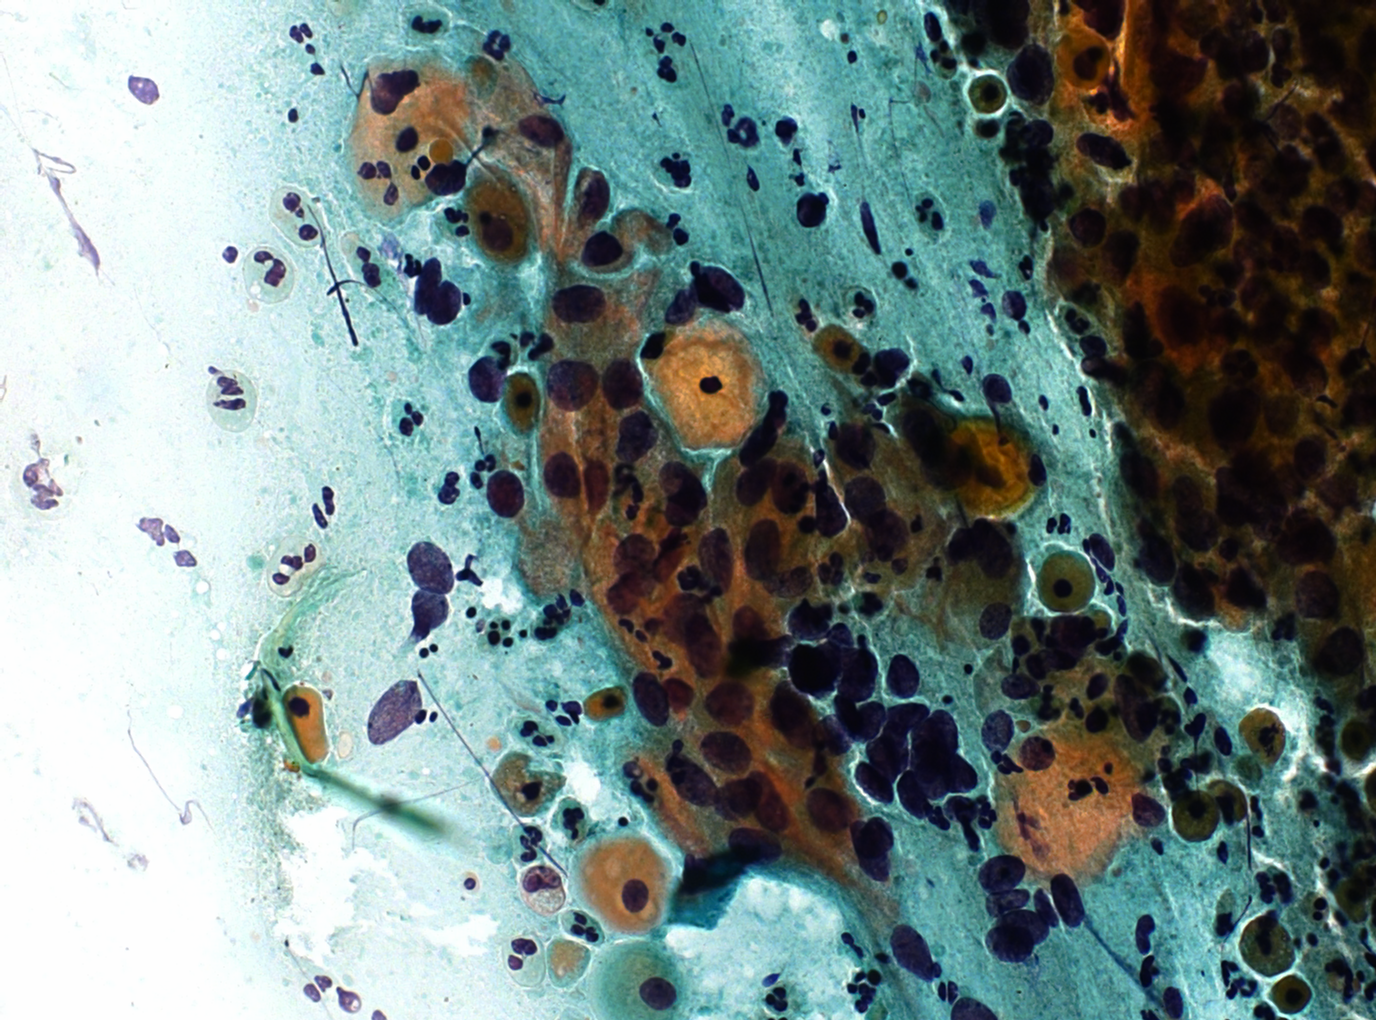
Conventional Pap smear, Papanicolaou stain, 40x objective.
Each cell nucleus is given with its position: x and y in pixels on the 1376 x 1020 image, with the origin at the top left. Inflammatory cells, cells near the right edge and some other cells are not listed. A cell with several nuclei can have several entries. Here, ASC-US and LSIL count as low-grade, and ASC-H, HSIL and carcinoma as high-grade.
- x=1037, y=57: high-grade
- x=1024, y=77: high-grade
- x=1180, y=78: high-grade
- x=542, y=134: NILM
- x=407, y=135: NILM
- x=1106, y=152: high-grade
- x=595, y=202: high-grade
- x=1089, y=228: high-grade
- x=1196, y=232: high-grade
- x=495, y=233: NILM
- x=602, y=245: high-grade
- x=1117, y=256: high-grade
- x=427, y=283: high-grade
- x=721, y=287: high-grade
- x=584, y=301: high-grade
- x=447, y=303: high-grade
- x=623, y=373: high-grade
- x=488, y=375: high-grade
- x=714, y=381: NILM
- x=572, y=385: high-grade
- x=1150, y=385: high-grade
- x=1173, y=407: high-grade
- x=633, y=431: high-grade
- x=857, y=443: high-grade
- x=950, y=464: high-grade
- x=596, y=476: high-grade
- x=756, y=476: high-grade
- x=791, y=485: high-grade
- x=505, y=493: high-grade
- x=873, y=499: high-grade
- x=1192, y=500: high-grade
- x=1199, y=524: high-grade
- x=893, y=536: high-grade
- x=762, y=541: high-grade
- x=1161, y=561: high-grade
- x=633, y=562: high-grade
- x=714, y=562: high-grade
- x=427, y=566: high-grade
- x=794, y=574: high-grade
- x=1066, y=588: NILM
- x=636, y=595: high-grade
- x=430, y=606: high-grade
- x=996, y=624: high-grade
- x=710, y=640: high-grade
- x=900, y=673: high-grade
- x=855, y=682: high-grade
- x=660, y=691: high-grade
- x=1129, y=697: high-grade
- x=729, y=704: high-grade
- x=394, y=712: high-grade
- x=789, y=715: high-grade
- x=1140, y=723: high-grade
- x=939, y=728: high-grade
- x=998, y=729: high-grade
- x=1037, y=753: high-grade
- x=729, y=760: high-grade
- x=882, y=760: high-grade
- x=953, y=772: high-grade
- x=927, y=778: high-grade
- x=692, y=779: high-grade
- x=532, y=791: NILM
- x=878, y=791: high-grade
- x=920, y=794: high-grade
- x=770, y=799: high-grade
- x=740, y=802: high-grade
- x=834, y=805: high-grade
- x=1199, y=806: NILM
- x=758, y=842: high-grade
- x=869, y=851: high-grade
- x=998, y=869: high-grade
- x=1004, y=893: high-grade
- x=638, y=896: NILM
- x=1062, y=898: high-grade
- x=1049, y=902: high-grade
- x=1026, y=925: high-grade
- x=1016, y=931: high-grade
- x=906, y=950: high-grade
- x=660, y=993: NILM
Listed nuclei by grade: 69 high-grade and 9 NILM.
Most severe finding listed: high-grade range, ASC-H to squamous cell carcinoma.